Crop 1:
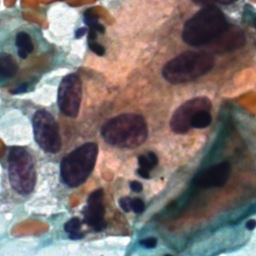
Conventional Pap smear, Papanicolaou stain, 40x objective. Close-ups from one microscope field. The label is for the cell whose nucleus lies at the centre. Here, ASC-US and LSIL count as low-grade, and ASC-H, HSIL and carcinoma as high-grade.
Interpretation: high-grade (ASC-H or worse).
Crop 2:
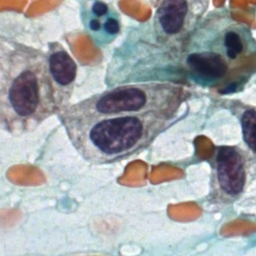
Classified as high-grade (ASC-H or worse).
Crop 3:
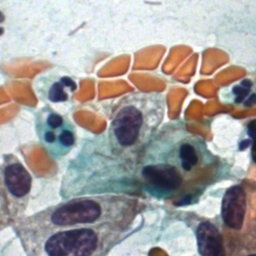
Interpretation: high-grade (ASC-H or worse).
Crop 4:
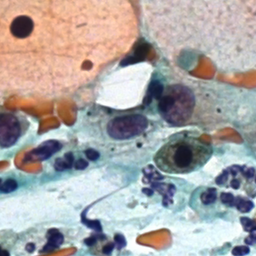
Interpretation: NILM.
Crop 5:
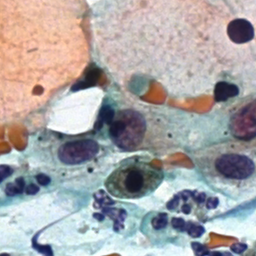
Classified as low-grade.
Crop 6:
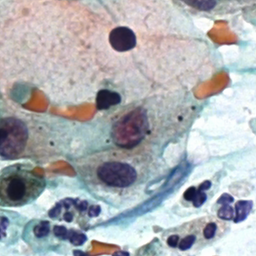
Seen here: low-grade.